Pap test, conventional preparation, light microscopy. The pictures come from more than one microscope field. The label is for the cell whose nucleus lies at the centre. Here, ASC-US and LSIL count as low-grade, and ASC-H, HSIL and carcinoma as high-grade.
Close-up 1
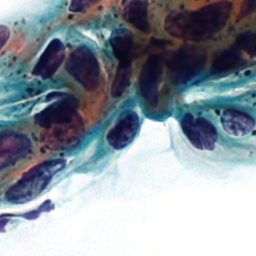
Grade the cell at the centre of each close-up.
Classified as high-grade range, ASC-H to squamous cell carcinoma.
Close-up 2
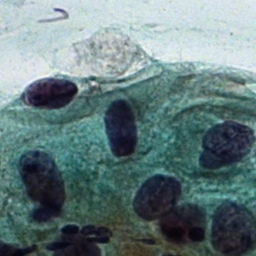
High-grade range, ASC-H to squamous cell carcinoma.
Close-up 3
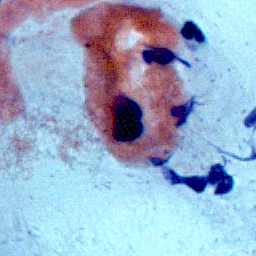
Seen here: low-grade range, ASC-US to LSIL.
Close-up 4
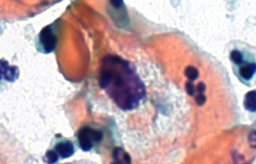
Interpretation: low-grade range, ASC-US to LSIL.